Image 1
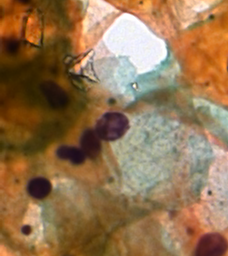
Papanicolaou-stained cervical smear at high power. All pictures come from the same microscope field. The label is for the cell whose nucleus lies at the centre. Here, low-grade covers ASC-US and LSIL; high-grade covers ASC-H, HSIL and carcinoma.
Grade: negative for intraepithelial lesion or malignancy (NILM)
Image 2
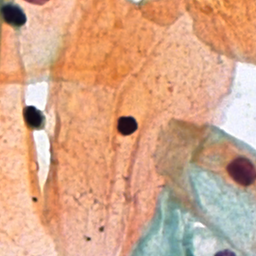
Grade: negative for intraepithelial lesion or malignancy (NILM)
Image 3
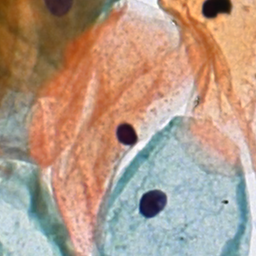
Grade: negative for intraepithelial lesion or malignancy (NILM)
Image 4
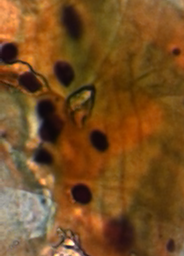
Grade: negative for intraepithelial lesion or malignancy (NILM)
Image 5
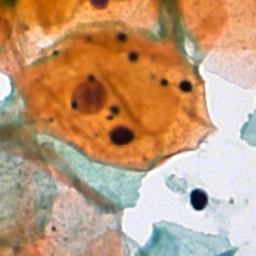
Grade: negative for intraepithelial lesion or malignancy (NILM)
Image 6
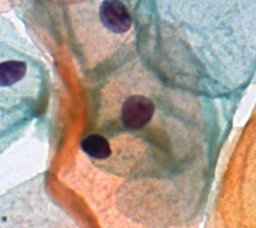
Grade: negative for intraepithelial lesion or malignancy (NILM)
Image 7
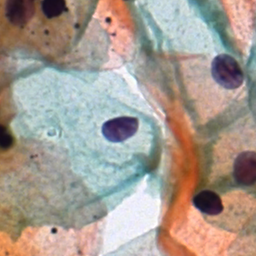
Grade: negative for intraepithelial lesion or malignancy (NILM)
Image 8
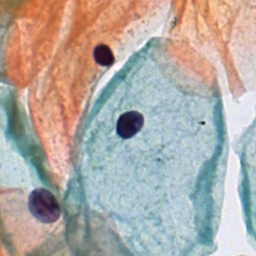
Grade: negative for intraepithelial lesion or malignancy (NILM)